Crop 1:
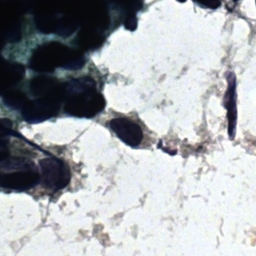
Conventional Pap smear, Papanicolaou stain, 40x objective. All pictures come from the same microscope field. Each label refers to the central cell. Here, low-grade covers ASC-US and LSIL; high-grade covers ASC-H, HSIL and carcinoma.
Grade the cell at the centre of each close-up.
Read as high-grade.
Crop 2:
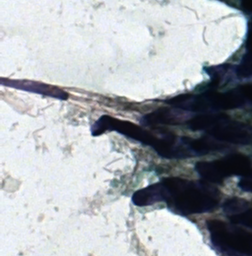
Read as high-grade.
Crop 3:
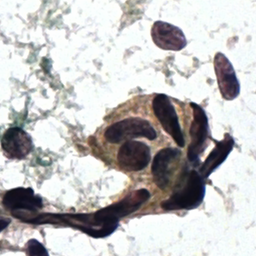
High-grade.
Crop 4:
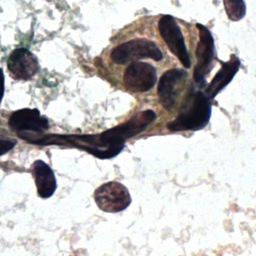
Seen here: high-grade.
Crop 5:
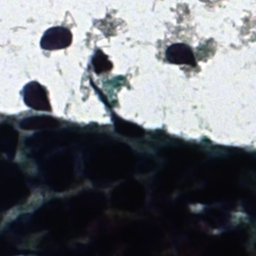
Interpretation: high-grade.
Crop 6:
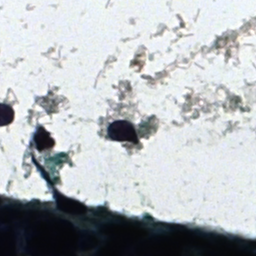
Interpretation: high-grade.
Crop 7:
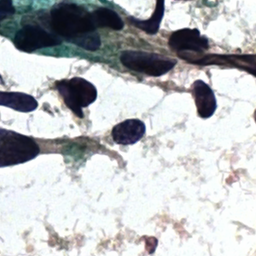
Classified as high-grade.
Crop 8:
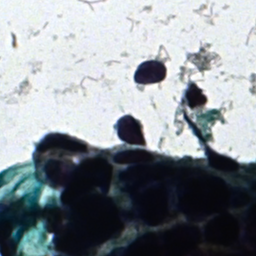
Seen here: high-grade.